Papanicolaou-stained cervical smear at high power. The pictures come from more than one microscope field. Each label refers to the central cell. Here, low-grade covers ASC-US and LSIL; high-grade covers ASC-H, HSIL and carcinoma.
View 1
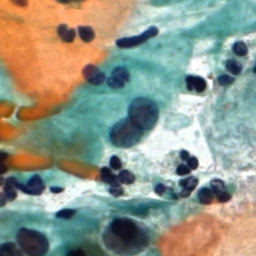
{"grade": "NILM"}
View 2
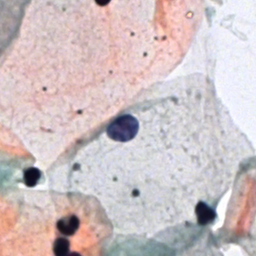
{"grade": "NILM"}
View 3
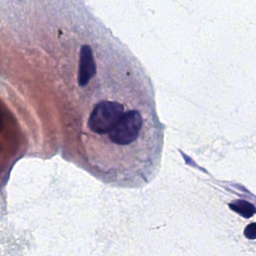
{"grade": "low-grade"}
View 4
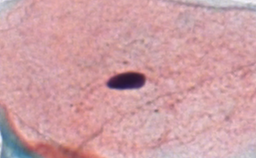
{"grade": "NILM"}
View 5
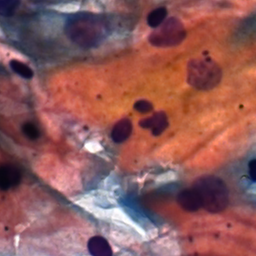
{"grade": "NILM"}
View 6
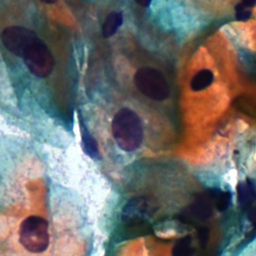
{"grade": "NILM"}
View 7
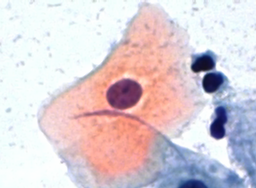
{"grade": "NILM"}
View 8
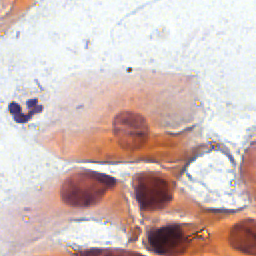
{"grade": "NILM"}